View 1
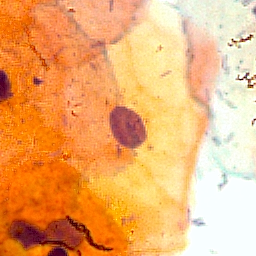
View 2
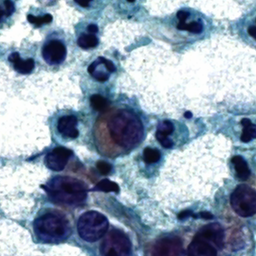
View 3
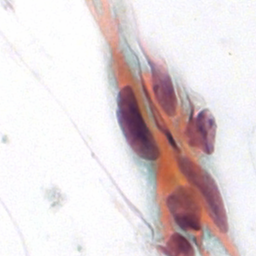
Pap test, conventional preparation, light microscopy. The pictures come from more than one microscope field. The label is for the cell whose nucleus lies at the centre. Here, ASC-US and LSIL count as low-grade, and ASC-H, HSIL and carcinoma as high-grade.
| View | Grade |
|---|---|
| 1 | NILM |
| 2 | high-grade squamous abnormality (ASC-H, HSIL or carcinoma) |
| 3 | high-grade squamous abnormality (ASC-H, HSIL or carcinoma) |